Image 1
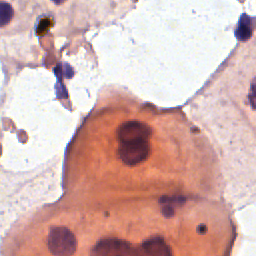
Papanicolaou-stained cervical smear at high power.
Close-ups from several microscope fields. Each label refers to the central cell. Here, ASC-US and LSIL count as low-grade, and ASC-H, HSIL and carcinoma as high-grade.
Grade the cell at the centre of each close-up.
Classified as NILM.
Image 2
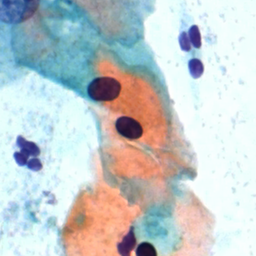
Classified as NILM.
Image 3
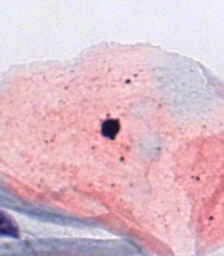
Read as NILM.
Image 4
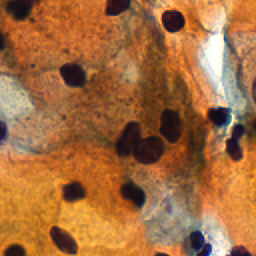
Read as NILM.
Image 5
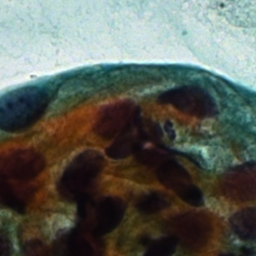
Seen here: high-grade squamous abnormality (ASC-H, HSIL or carcinoma).